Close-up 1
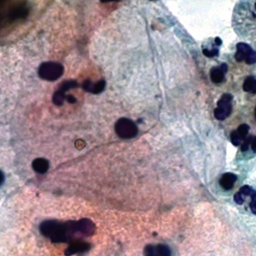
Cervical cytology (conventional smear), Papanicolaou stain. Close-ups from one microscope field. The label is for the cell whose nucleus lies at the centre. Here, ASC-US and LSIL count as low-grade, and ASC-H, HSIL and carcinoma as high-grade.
Interpretation: NILM.
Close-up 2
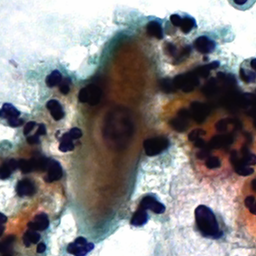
Interpretation: atypical or low-grade squamous change (ASC-US or LSIL).
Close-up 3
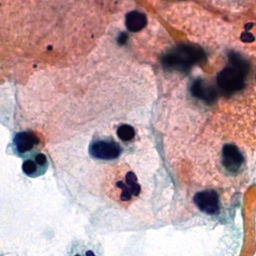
Read as NILM.
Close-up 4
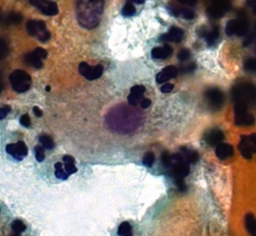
Atypical or low-grade squamous change (ASC-US or LSIL).
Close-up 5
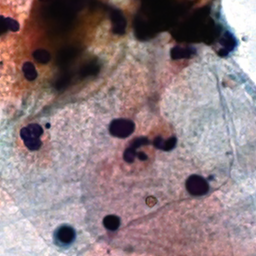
Classified as NILM.
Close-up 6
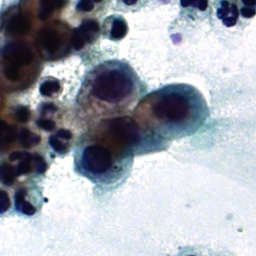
Classified as high-grade range, ASC-H to squamous cell carcinoma.